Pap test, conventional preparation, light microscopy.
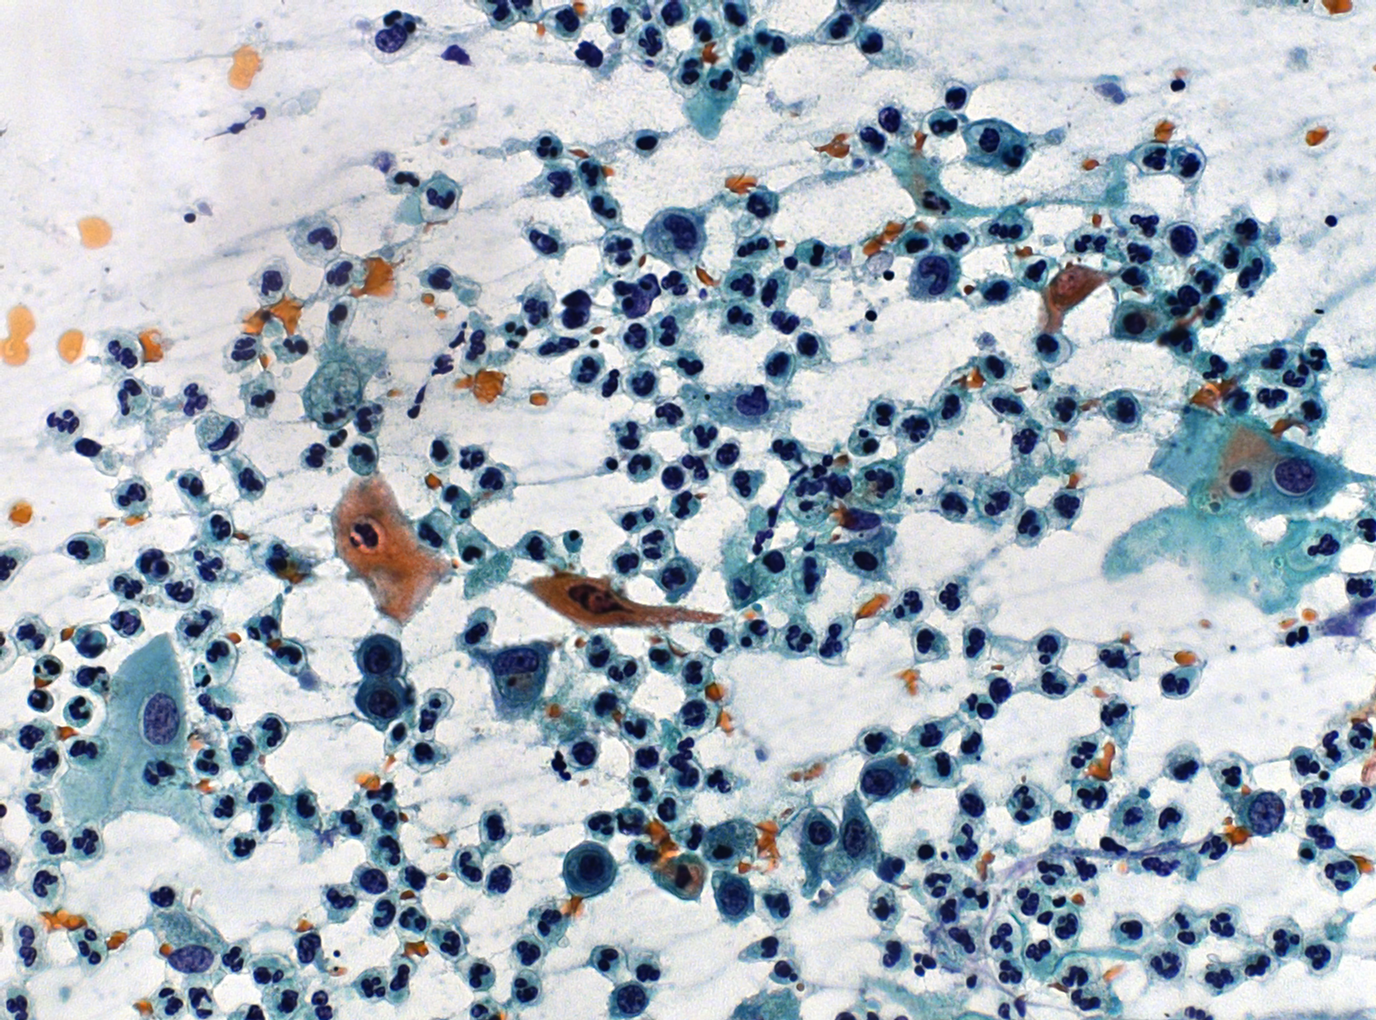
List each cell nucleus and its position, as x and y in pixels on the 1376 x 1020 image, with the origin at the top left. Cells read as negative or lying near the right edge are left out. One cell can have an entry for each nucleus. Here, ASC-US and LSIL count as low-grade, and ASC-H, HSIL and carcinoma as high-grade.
1. High-grade: x=1074, y=280
2. Low-grade: x=368, y=532
3. High-grade: x=593, y=601
4. High-grade: x=379, y=654
5. High-grade: x=518, y=657
6. High-grade: x=380, y=702
7. Low-grade: x=163, y=714
8. High-grade: x=882, y=785
9. High-grade: x=1269, y=813
10. High-grade: x=819, y=836
11. High-grade: x=860, y=841
12. High-grade: x=594, y=862
13. High-grade: x=733, y=898
14. Low-grade: x=187, y=956
Highest grade among these cells: high-grade (ASC-H or worse).